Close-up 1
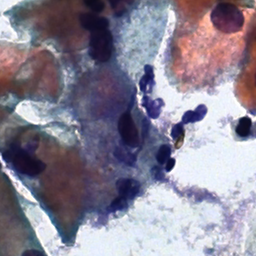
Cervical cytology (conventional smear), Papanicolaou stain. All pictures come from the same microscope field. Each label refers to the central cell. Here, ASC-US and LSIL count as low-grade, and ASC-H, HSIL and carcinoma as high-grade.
Grade: negative (NILM)
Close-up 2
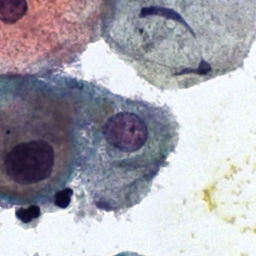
Grade: atypical or low-grade squamous change (ASC-US or LSIL)
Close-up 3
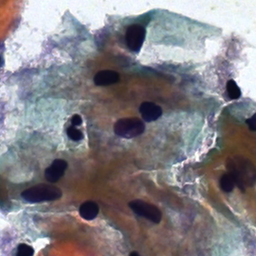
Grade: negative (NILM)
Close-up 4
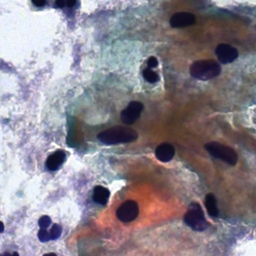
Grade: negative (NILM)